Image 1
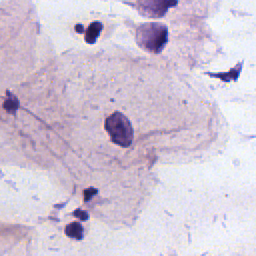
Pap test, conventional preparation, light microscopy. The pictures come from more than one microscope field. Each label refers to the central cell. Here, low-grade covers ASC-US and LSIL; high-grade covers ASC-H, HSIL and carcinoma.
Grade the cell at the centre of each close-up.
Classified as negative (NILM).
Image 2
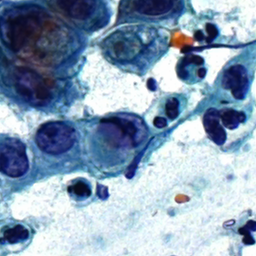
Classified as high-grade squamous abnormality (ASC-H, HSIL or carcinoma).
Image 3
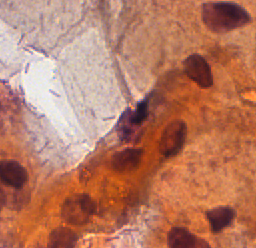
Interpretation: negative (NILM).
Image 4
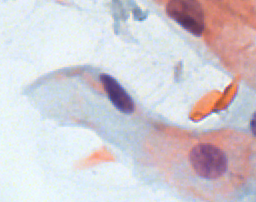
Classified as negative (NILM).
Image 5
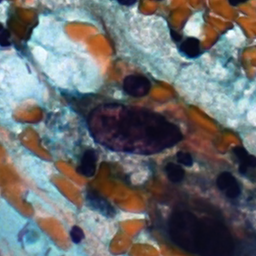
Interpretation: high-grade squamous abnormality (ASC-H, HSIL or carcinoma).